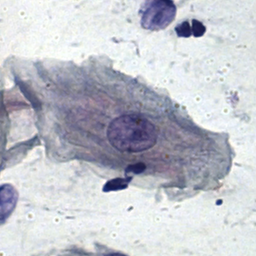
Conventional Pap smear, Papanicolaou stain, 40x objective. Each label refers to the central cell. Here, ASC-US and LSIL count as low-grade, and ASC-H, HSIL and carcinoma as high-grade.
Grade: low-grade range, ASC-US to LSIL